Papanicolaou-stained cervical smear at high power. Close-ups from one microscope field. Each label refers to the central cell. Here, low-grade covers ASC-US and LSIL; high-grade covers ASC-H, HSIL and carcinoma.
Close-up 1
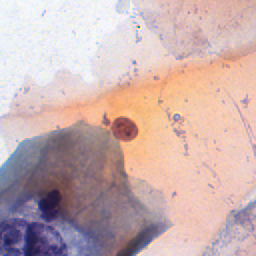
Grade: NILM
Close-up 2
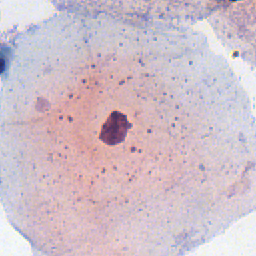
Grade: NILM
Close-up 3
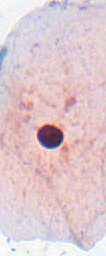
Grade: NILM
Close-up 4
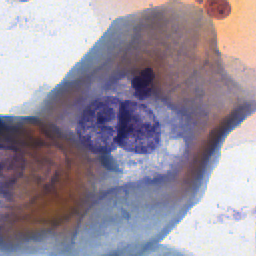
Grade: atypical or low-grade squamous change (ASC-US or LSIL)